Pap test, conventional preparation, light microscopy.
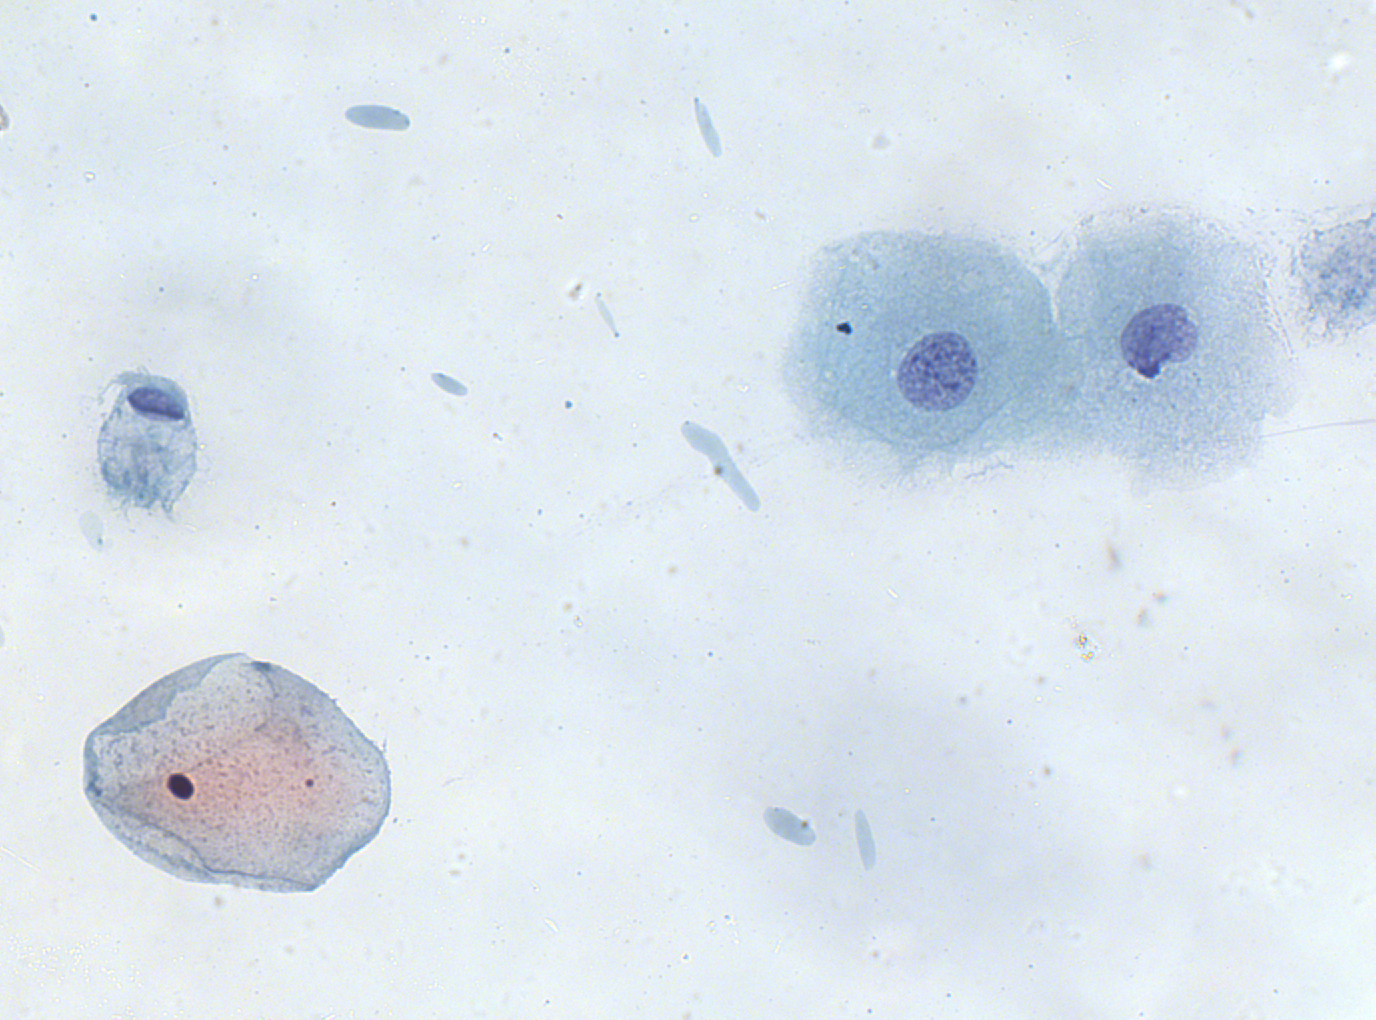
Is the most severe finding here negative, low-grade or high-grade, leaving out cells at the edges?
Atypical or low-grade squamous change (ASC-US or LSIL).
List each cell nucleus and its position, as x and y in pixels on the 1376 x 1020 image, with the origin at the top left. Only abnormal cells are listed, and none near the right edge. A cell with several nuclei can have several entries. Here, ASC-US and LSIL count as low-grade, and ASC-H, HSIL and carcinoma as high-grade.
- x=1157, y=335: atypical or low-grade squamous change (ASC-US or LSIL)
- x=943, y=372: atypical or low-grade squamous change (ASC-US or LSIL)